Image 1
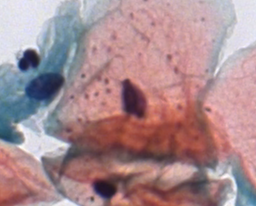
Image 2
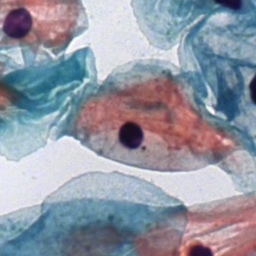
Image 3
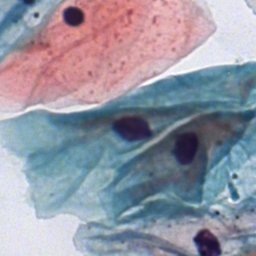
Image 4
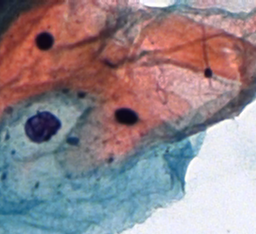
Conventional Pap smear, Papanicolaou stain, 40x objective.
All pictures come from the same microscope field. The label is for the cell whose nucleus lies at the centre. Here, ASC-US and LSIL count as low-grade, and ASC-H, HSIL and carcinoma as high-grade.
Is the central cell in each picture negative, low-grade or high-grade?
Image 1: negative (NILM)
Image 2: negative (NILM)
Image 3: negative (NILM)
Image 4: negative (NILM)